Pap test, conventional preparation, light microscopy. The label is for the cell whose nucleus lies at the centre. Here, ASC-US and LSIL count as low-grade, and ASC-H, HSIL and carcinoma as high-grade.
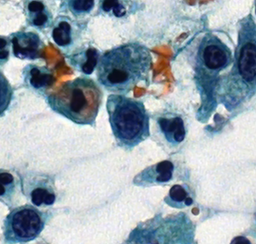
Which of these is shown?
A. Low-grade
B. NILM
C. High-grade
C. High-grade